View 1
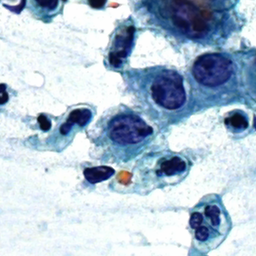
Cervical cytology (conventional smear), Papanicolaou stain.
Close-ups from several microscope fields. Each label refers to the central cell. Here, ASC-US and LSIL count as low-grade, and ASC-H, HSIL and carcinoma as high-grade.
Classified as high-grade squamous abnormality (ASC-H, HSIL or carcinoma).
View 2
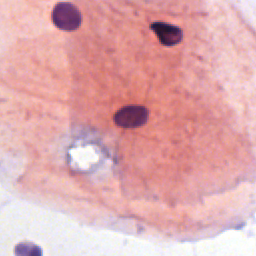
NILM.
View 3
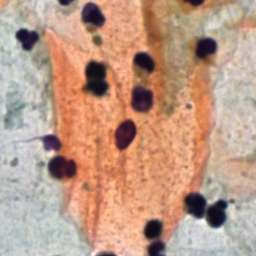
NILM.
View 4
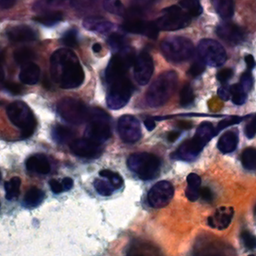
Seen here: high-grade squamous abnormality (ASC-H, HSIL or carcinoma).
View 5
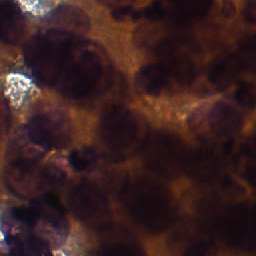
Read as high-grade squamous abnormality (ASC-H, HSIL or carcinoma).
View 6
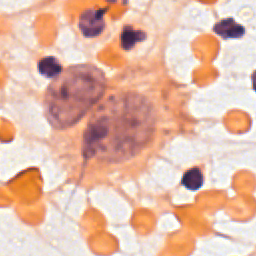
Low-grade (ASC-US or LSIL).